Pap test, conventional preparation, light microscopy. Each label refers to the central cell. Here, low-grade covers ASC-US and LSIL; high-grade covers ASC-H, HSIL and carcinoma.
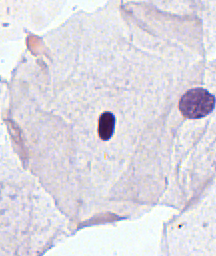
{"grade": "NILM"}